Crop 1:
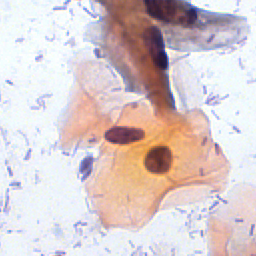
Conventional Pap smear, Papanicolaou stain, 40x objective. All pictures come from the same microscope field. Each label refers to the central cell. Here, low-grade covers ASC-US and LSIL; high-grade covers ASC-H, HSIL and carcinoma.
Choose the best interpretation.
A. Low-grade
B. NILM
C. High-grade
B. NILM
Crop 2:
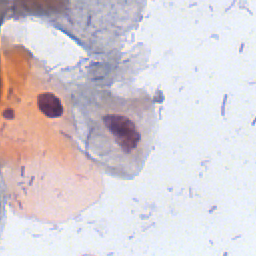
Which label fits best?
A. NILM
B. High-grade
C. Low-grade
C. Low-grade
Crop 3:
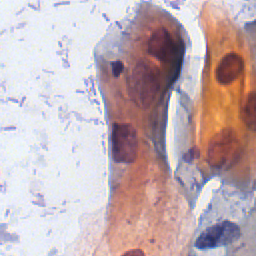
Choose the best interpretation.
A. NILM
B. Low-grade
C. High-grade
B. Low-grade